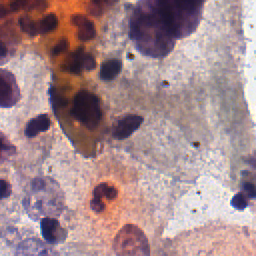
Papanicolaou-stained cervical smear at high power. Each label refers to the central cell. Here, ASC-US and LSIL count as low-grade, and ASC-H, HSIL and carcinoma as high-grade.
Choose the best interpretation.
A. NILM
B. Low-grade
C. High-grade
A. NILM